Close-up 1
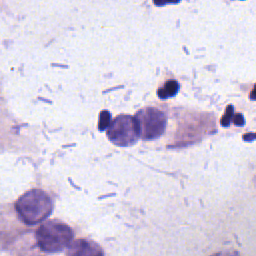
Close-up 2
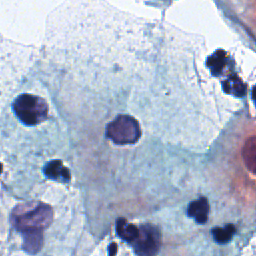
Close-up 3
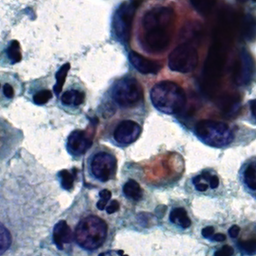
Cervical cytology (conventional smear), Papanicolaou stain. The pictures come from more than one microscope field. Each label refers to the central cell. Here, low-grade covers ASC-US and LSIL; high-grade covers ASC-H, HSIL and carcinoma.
Close-up 1: negative (NILM)
Close-up 2: negative (NILM)
Close-up 3: high-grade